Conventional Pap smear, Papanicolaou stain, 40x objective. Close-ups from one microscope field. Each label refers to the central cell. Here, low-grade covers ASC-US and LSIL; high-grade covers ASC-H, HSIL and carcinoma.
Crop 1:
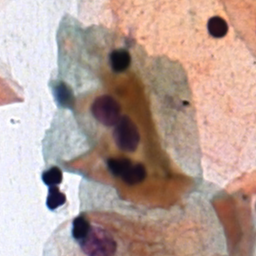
Classified as NILM.
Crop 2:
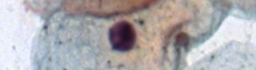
Seen here: NILM.
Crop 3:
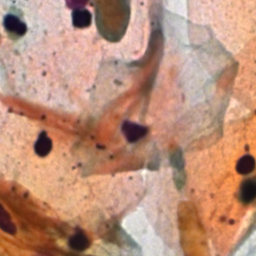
Seen here: NILM.
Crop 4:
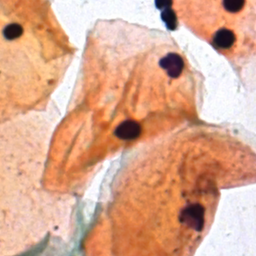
Read as NILM.
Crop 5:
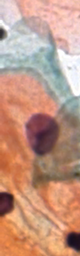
Seen here: NILM.
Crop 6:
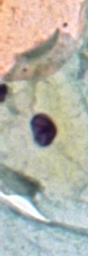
Read as NILM.